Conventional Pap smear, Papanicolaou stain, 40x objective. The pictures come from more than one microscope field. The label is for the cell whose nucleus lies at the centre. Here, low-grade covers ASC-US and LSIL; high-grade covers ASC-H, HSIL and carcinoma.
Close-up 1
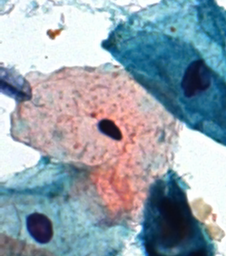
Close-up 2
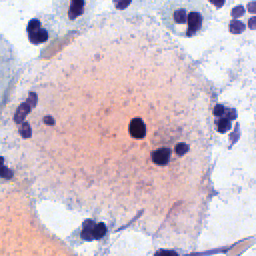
Close-up 1: negative for intraepithelial lesion or malignancy (NILM)
Close-up 2: negative for intraepithelial lesion or malignancy (NILM)